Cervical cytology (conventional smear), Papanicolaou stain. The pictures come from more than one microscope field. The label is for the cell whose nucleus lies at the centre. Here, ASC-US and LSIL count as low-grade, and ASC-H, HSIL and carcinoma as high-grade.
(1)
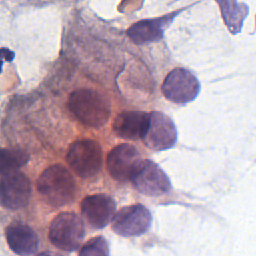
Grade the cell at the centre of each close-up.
Interpretation: negative (NILM).
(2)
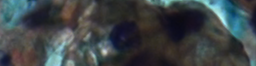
Negative (NILM).
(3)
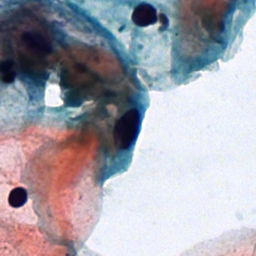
Seen here: negative (NILM).
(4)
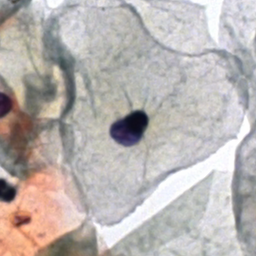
Read as negative (NILM).
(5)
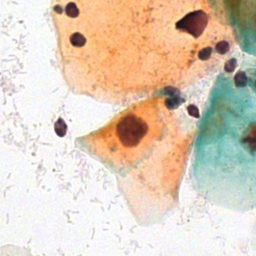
Read as negative (NILM).